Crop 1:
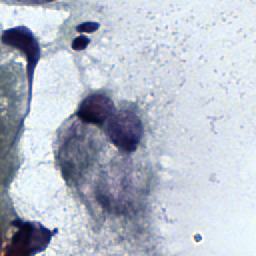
Cervical cytology (conventional smear), Papanicolaou stain.
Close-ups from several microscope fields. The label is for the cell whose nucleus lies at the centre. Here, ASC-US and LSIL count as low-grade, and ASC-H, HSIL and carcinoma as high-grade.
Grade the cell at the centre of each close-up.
Seen here: NILM.
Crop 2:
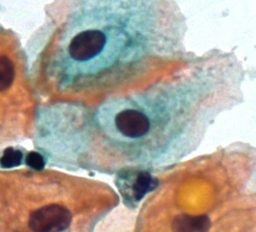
Interpretation: NILM.
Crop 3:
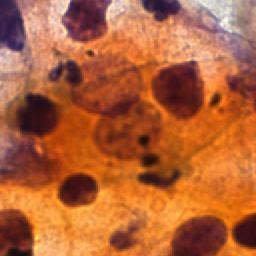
Classified as low-grade.
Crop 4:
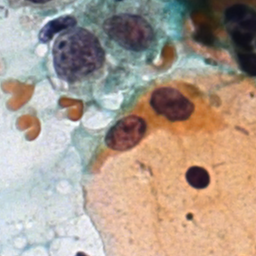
Classified as high-grade (ASC-H or worse).
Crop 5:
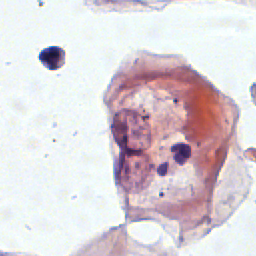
Interpretation: low-grade.
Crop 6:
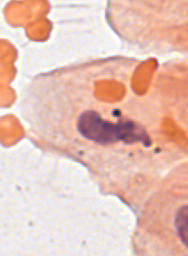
Low-grade.